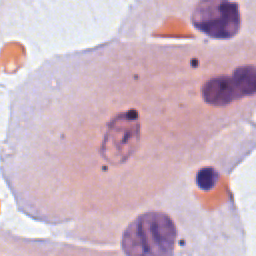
Conventional Pap smear, Papanicolaou stain, 40x objective.
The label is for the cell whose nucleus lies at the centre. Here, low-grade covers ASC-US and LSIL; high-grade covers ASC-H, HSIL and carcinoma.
Read as atypical or low-grade squamous change (ASC-US or LSIL).